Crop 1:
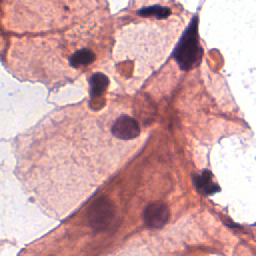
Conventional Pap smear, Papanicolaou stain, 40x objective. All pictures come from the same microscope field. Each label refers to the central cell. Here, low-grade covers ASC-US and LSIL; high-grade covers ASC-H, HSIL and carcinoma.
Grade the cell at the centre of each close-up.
Read as negative for intraepithelial lesion or malignancy (NILM).
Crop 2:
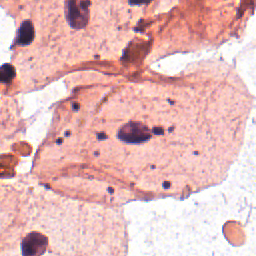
Interpretation: negative for intraepithelial lesion or malignancy (NILM).
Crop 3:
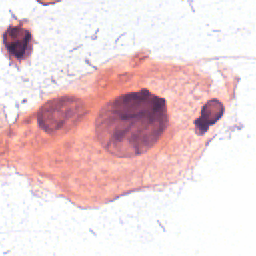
Low-grade (ASC-US or LSIL).
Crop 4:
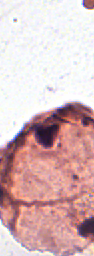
Negative for intraepithelial lesion or malignancy (NILM).
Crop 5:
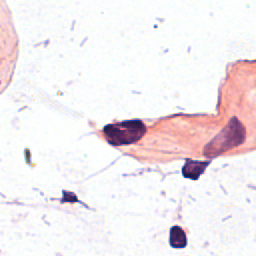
Negative for intraepithelial lesion or malignancy (NILM).